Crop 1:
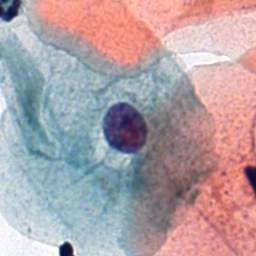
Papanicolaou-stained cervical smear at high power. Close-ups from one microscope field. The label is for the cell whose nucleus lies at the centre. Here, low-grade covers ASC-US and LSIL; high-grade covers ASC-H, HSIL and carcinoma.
Interpretation: low-grade (ASC-US or LSIL).
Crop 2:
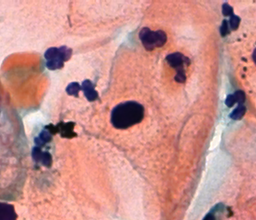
Negative (NILM).
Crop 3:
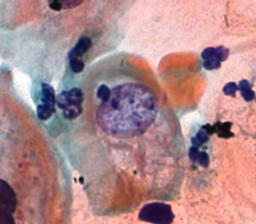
Read as low-grade (ASC-US or LSIL).